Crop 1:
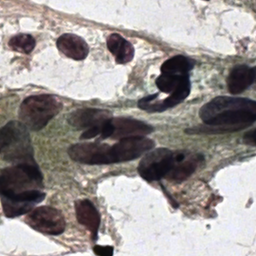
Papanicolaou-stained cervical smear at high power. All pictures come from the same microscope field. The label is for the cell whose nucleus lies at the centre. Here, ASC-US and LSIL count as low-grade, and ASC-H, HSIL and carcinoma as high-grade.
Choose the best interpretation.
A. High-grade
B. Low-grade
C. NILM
A. High-grade
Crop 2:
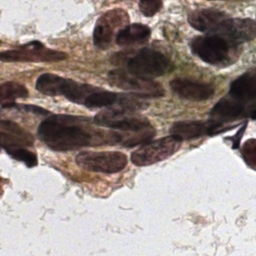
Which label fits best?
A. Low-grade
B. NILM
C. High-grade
C. High-grade